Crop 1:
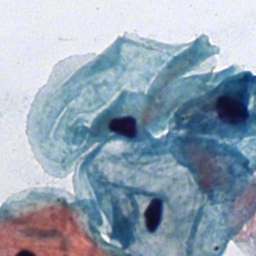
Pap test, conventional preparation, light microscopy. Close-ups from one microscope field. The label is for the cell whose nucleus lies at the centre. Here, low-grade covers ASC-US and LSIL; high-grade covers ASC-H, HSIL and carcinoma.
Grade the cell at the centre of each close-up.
Classified as negative (NILM).
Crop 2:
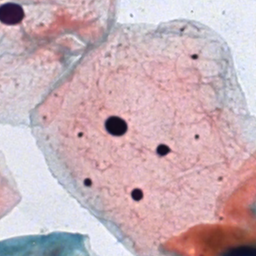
Interpretation: negative (NILM).
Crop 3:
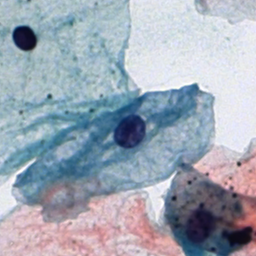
Read as negative (NILM).
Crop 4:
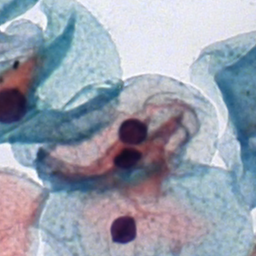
Seen here: negative (NILM).